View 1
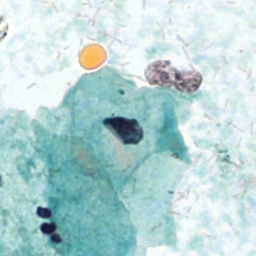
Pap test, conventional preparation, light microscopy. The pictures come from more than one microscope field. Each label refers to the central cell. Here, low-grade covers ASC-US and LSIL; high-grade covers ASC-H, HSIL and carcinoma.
Classified as negative for intraepithelial lesion or malignancy (NILM).
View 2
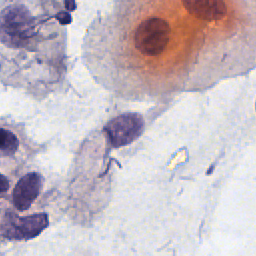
Interpretation: negative for intraepithelial lesion or malignancy (NILM).